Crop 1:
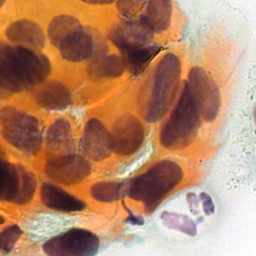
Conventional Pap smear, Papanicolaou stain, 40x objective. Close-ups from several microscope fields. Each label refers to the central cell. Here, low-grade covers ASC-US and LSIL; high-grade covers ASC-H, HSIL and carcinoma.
{"grade": "high-grade"}
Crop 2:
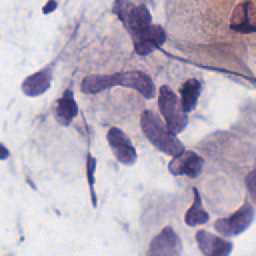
{"grade": "NILM"}
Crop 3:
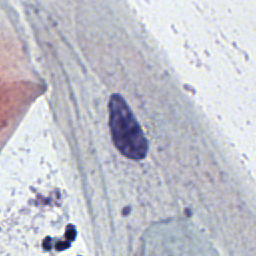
{"grade": "low-grade"}
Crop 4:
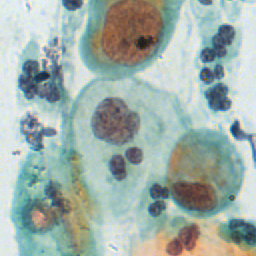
{"grade": "NILM"}
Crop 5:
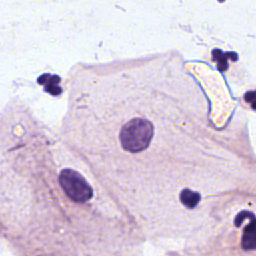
{"grade": "NILM"}